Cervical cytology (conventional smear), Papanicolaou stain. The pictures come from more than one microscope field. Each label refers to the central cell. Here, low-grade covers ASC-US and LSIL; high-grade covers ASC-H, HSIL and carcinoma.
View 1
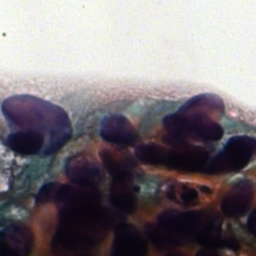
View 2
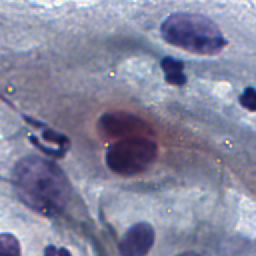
View 1: high-grade range, ASC-H to squamous cell carcinoma
View 2: low-grade range, ASC-US to LSIL